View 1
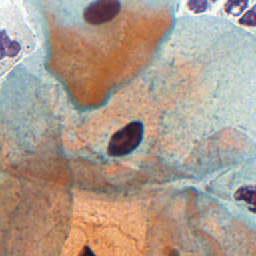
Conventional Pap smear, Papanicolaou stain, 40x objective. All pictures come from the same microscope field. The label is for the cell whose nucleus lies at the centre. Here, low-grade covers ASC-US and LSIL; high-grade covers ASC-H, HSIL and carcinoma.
Grade: NILM
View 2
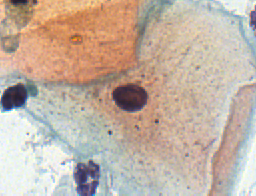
Grade: NILM